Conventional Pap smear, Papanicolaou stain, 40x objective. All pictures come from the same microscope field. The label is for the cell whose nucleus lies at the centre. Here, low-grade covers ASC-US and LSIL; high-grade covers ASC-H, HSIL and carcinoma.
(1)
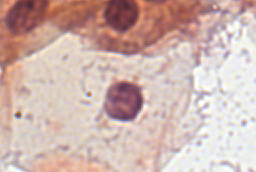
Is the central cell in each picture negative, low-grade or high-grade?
Seen here: NILM.
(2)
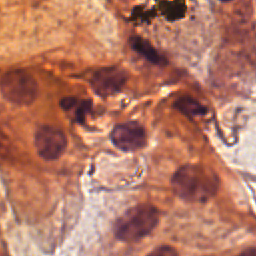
Classified as NILM.
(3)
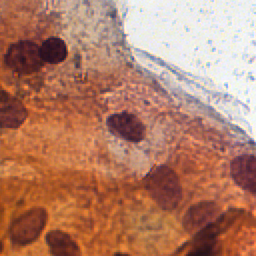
Seen here: NILM.
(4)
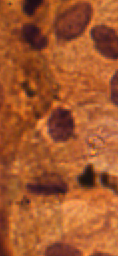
Seen here: NILM.
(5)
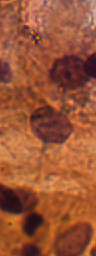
Seen here: NILM.
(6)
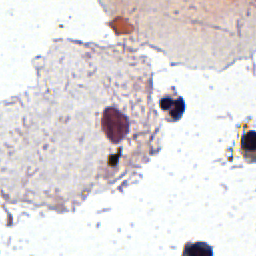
Read as NILM.